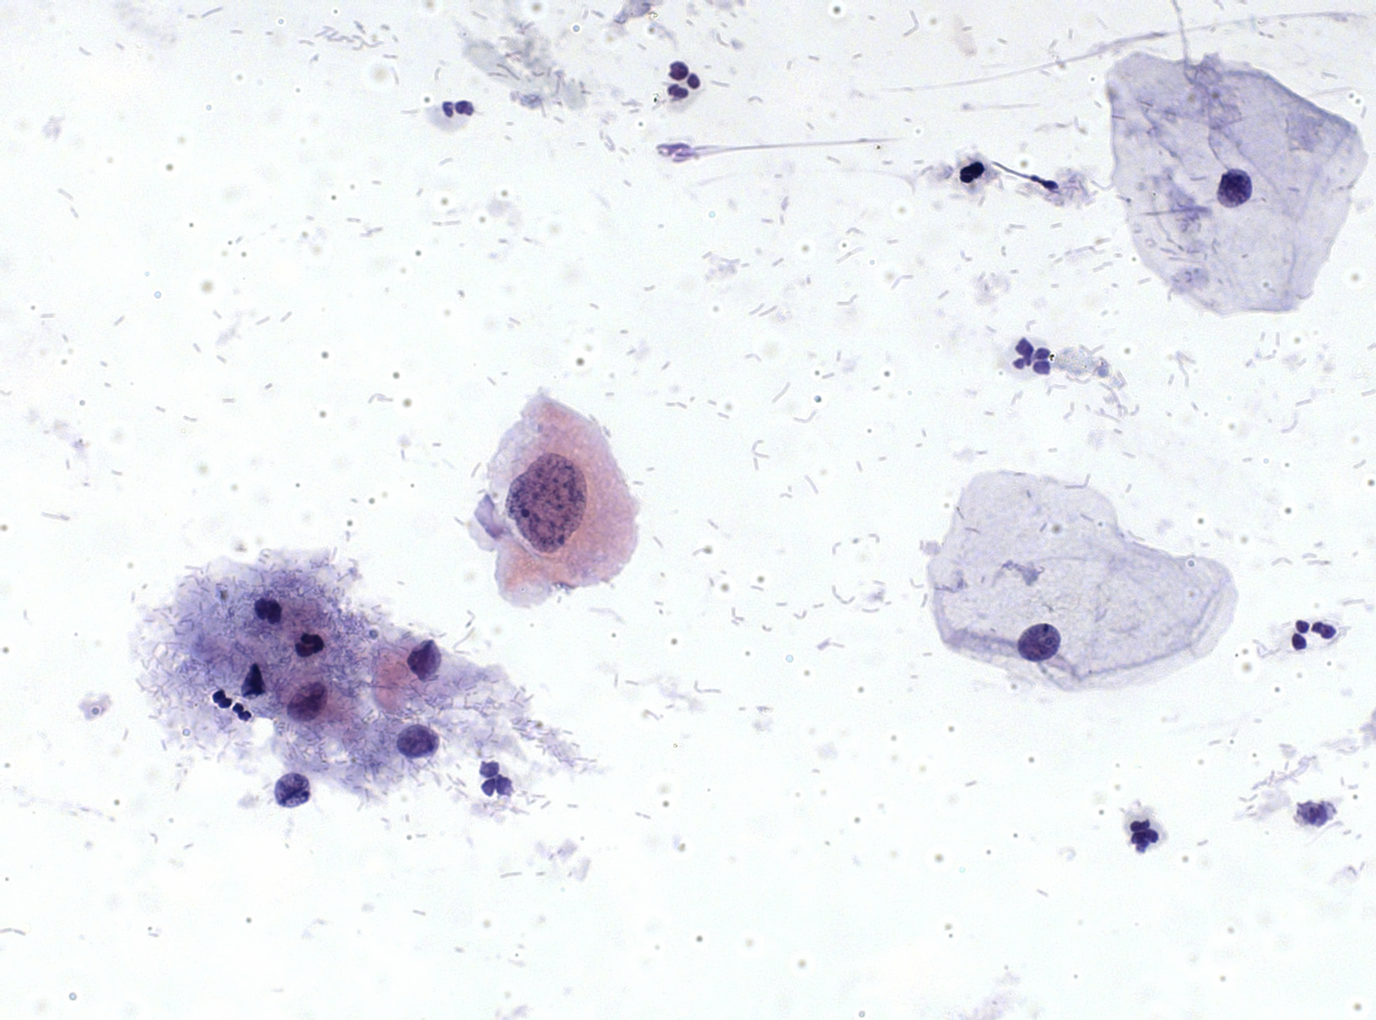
Papanicolaou-stained cervical smear at high power.
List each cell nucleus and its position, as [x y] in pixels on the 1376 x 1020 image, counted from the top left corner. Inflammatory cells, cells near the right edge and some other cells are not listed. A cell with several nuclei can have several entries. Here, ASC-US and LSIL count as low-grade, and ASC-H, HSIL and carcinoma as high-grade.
1. NILM: [1233 185]
2. Low-grade: [547 501]
3. NILM: [1038 642]
4. NILM: [427 661]
5. NILM: [309 696]
6. NILM: [418 741]
7. NILM: [295 787]
Listed nuclei by grade: 6 NILM and 1 low-grade.
Most severe finding listed: low-grade range, ASC-US to LSIL.